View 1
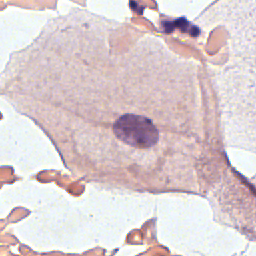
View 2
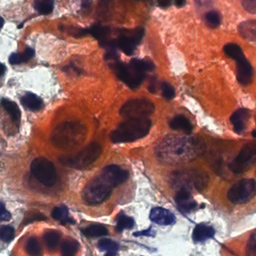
Papanicolaou-stained cervical smear at high power.
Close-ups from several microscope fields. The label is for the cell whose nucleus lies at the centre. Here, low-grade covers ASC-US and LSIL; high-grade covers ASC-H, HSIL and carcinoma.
View 1: negative for intraepithelial lesion or malignancy (NILM)
View 2: high-grade squamous abnormality (ASC-H, HSIL or carcinoma)